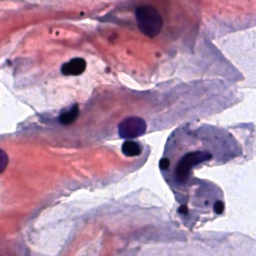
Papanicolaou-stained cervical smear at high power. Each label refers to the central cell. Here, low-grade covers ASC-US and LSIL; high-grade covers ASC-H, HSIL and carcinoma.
Negative for intraepithelial lesion or malignancy (NILM).